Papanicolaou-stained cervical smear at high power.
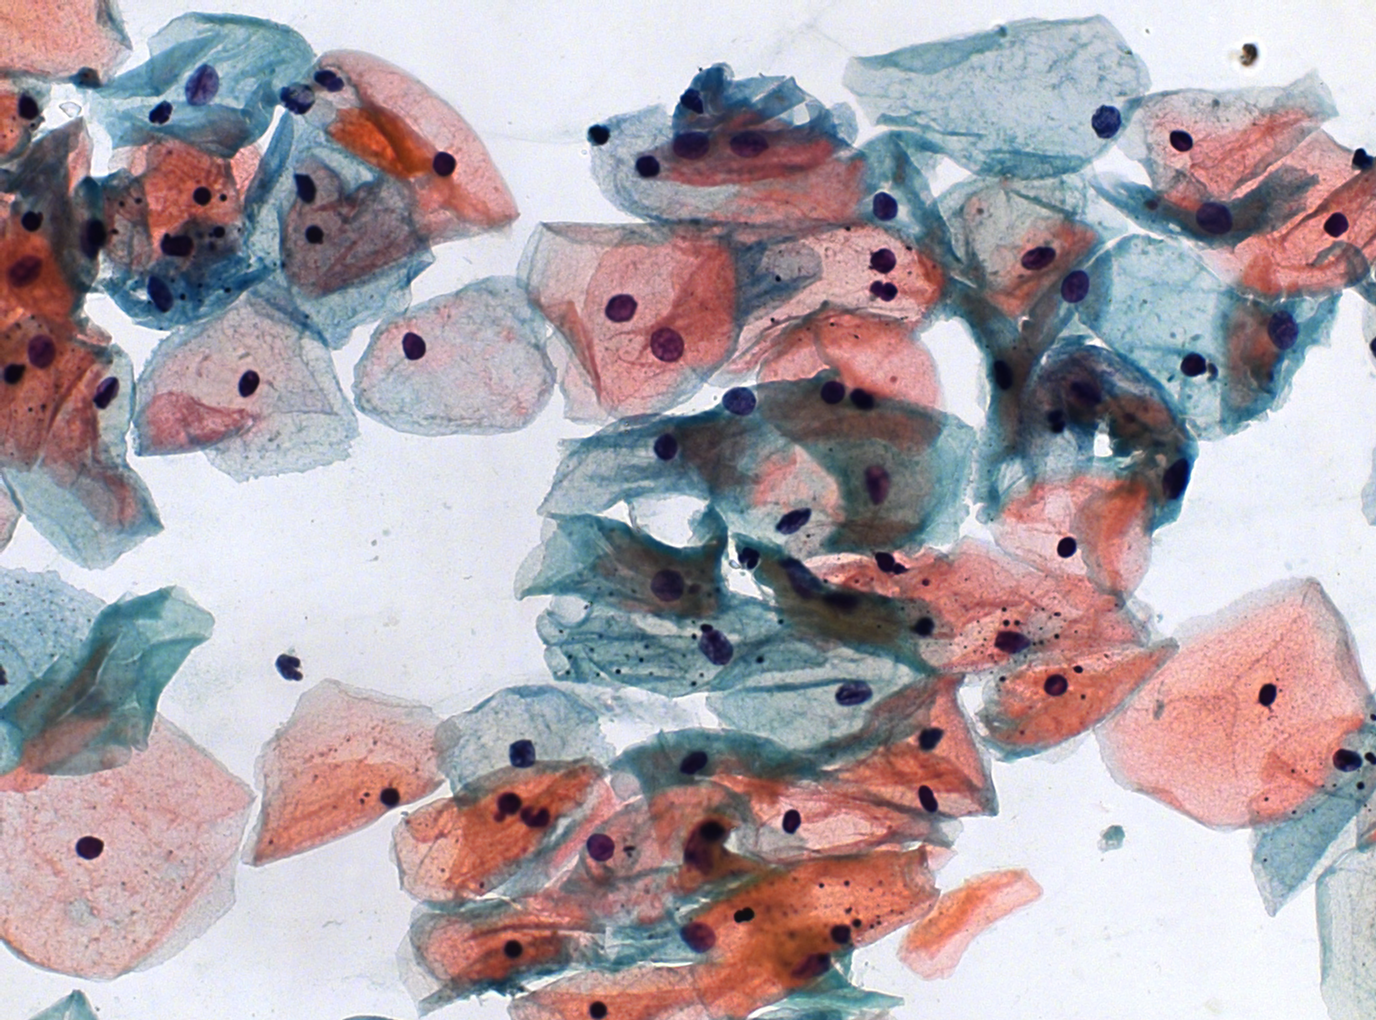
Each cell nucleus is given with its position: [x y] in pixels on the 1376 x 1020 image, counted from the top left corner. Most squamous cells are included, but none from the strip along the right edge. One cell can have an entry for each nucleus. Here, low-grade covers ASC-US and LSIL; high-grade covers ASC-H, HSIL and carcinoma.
- [201 82]: NILM
- [1112 120]: NILM
- [1187 138]: NILM
- [752 144]: NILM
- [693 145]: NILM
- [445 160]: NILM
- [647 163]: NILM
- [203 197]: NILM
- [889 200]: NILM
- [1219 216]: NILM
- [316 234]: NILM
- [181 244]: NILM
- [1040 258]: NILM
- [26 268]: NILM
- [1077 291]: NILM
- [163 297]: NILM
- [621 307]: NILM
- [412 345]: NILM
- [670 345]: NILM
- [42 348]: NILM
- [1193 363]: NILM
- [255 384]: NILM
- [110 390]: NILM
- [832 392]: NILM
- [750 398]: NILM
- [664 448]: NILM
- [1177 478]: NILM
- [878 485]: NILM
- [796 518]: NILM
- [1068 545]: NILM
- [668 582]: NILM
- [1016 639]: NILM
- [717 645]: NILM
- [1061 685]: NILM
- [854 693]: NILM
- [1268 694]: NILM
- [927 735]: NILM
- [525 750]: NILM
- [697 760]: NILM
- [931 796]: NILM
- [395 797]: NILM
- [514 802]: NILM
- [793 819]: NILM
- [597 845]: NILM
- [88 850]: NILM
- [843 932]: NILM
- [701 937]: NILM
- [517 946]: NILM
- [814 964]: NILM
- [598 1012]: NILM
Highest grade among these cells: negative for intraepithelial lesion or malignancy (NILM).